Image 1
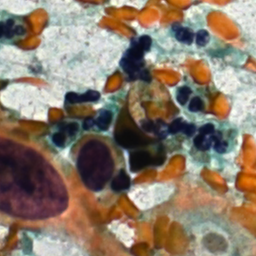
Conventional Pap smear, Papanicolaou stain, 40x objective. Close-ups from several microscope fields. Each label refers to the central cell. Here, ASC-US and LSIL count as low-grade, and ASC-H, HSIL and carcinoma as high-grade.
Interpretation: high-grade (ASC-H or worse).
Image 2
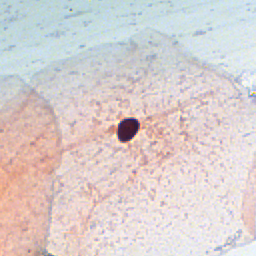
Read as negative for intraepithelial lesion or malignancy (NILM).
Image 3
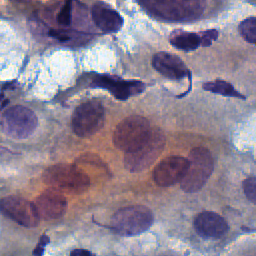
Seen here: negative for intraepithelial lesion or malignancy (NILM).
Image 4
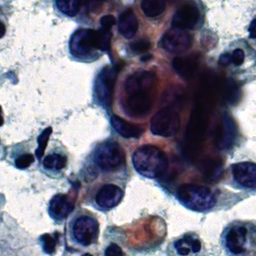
Classified as high-grade (ASC-H or worse).
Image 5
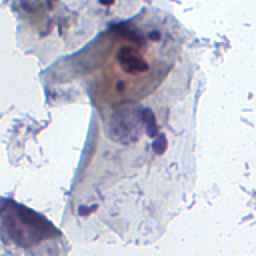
Read as negative for intraepithelial lesion or malignancy (NILM).